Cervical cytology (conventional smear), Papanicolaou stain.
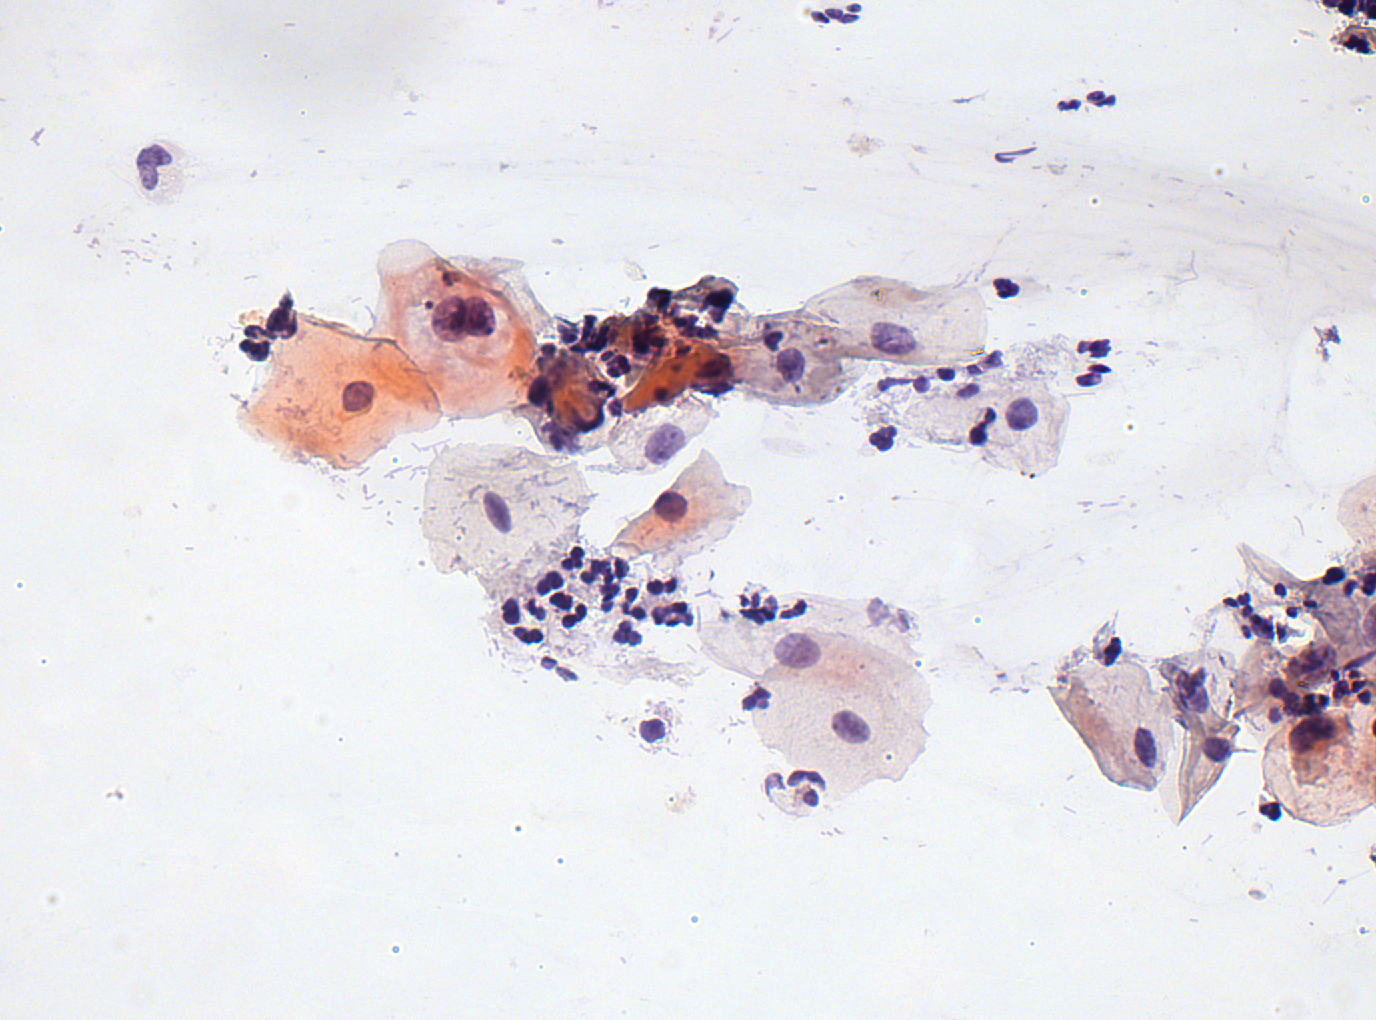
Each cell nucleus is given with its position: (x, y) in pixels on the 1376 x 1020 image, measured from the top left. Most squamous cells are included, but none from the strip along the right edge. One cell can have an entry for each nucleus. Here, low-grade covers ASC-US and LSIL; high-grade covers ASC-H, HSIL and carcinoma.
Atypical or low-grade squamous change (ASC-US or LSIL): (479, 316); (448, 322)
NILM: (899, 333); (802, 357); (359, 389); (1031, 413); (654, 442); (671, 498); (490, 510); (788, 647); (1198, 690); (859, 730); (1142, 735); (1214, 747)
Listed nuclei by grade: 12 NILM and 2 low-grade.
Highest grade among these cells: low-grade (ASC-US or LSIL).